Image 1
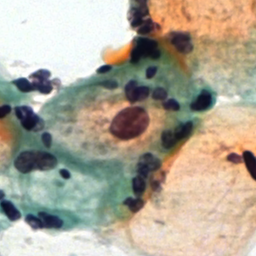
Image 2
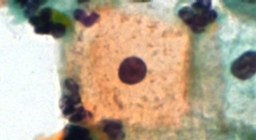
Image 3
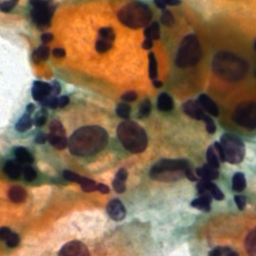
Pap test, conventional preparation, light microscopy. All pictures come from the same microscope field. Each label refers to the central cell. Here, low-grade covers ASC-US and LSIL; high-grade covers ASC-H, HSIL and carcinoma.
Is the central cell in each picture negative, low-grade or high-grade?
Image 1: negative for intraepithelial lesion or malignancy (NILM)
Image 2: negative for intraepithelial lesion or malignancy (NILM)
Image 3: negative for intraepithelial lesion or malignancy (NILM)